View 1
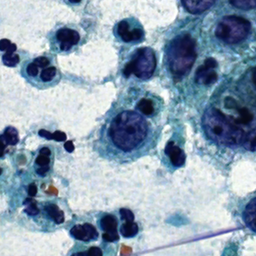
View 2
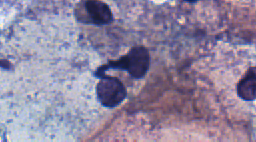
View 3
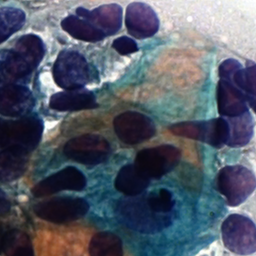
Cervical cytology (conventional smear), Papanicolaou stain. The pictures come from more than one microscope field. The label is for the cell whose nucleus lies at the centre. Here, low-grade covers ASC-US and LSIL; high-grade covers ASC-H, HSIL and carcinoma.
View 1: high-grade (ASC-H or worse)
View 2: NILM
View 3: high-grade (ASC-H or worse)